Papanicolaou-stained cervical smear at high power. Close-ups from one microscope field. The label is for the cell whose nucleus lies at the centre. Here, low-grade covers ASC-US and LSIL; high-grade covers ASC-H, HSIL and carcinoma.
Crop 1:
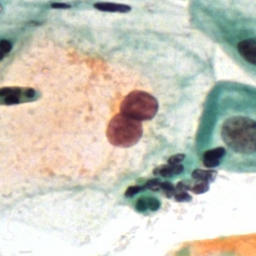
Seen here: negative for intraepithelial lesion or malignancy (NILM).
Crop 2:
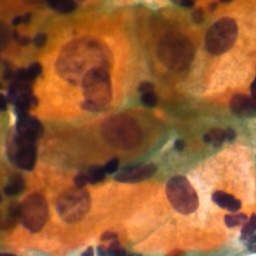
Negative for intraepithelial lesion or malignancy (NILM).
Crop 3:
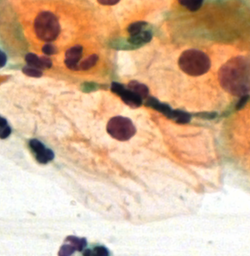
Read as negative for intraepithelial lesion or malignancy (NILM).
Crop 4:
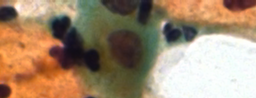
Interpretation: negative for intraepithelial lesion or malignancy (NILM).